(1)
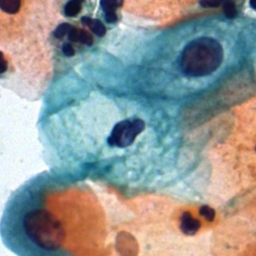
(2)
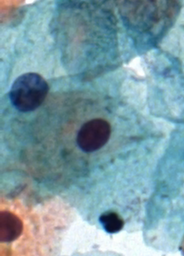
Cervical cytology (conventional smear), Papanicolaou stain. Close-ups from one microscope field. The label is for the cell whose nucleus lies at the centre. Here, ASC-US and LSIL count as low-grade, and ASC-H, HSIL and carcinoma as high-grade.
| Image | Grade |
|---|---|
| 1 | NILM |
| 2 | NILM |